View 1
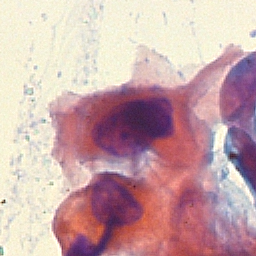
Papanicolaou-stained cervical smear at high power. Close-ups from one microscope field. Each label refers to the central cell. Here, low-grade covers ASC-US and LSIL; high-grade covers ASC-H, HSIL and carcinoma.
Grade: low-grade
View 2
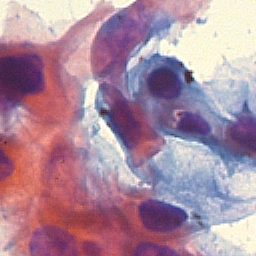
Grade: low-grade